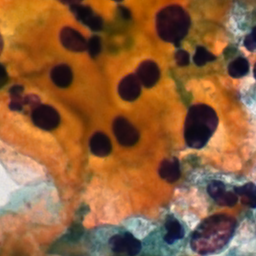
Conventional Pap smear, Papanicolaou stain, 40x objective.
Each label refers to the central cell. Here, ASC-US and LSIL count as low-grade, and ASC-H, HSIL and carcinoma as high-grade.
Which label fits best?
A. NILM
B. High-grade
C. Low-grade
C. Low-grade